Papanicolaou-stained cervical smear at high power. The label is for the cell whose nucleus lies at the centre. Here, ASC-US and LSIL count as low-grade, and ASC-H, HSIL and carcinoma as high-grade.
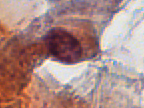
Negative for intraepithelial lesion or malignancy (NILM).